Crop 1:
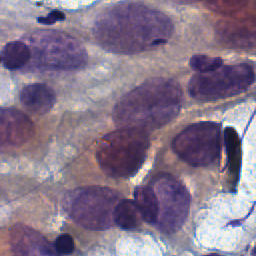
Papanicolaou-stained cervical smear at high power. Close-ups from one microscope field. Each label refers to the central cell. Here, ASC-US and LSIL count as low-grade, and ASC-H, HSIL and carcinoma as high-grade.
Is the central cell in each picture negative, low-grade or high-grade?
Classified as high-grade (ASC-H or worse).
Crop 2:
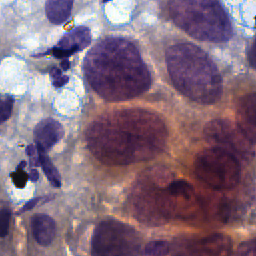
Seen here: high-grade (ASC-H or worse).